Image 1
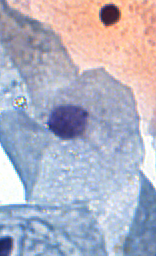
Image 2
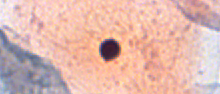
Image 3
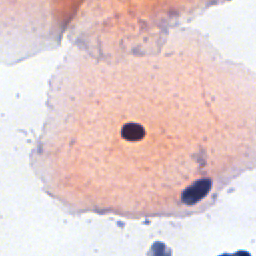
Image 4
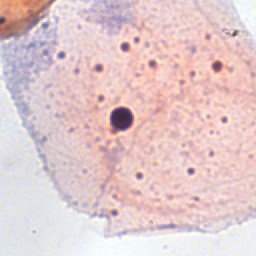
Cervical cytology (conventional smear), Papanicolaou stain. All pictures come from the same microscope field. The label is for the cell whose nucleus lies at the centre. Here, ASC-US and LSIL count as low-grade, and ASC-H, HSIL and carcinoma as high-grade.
Image 1: NILM
Image 2: NILM
Image 3: NILM
Image 4: NILM